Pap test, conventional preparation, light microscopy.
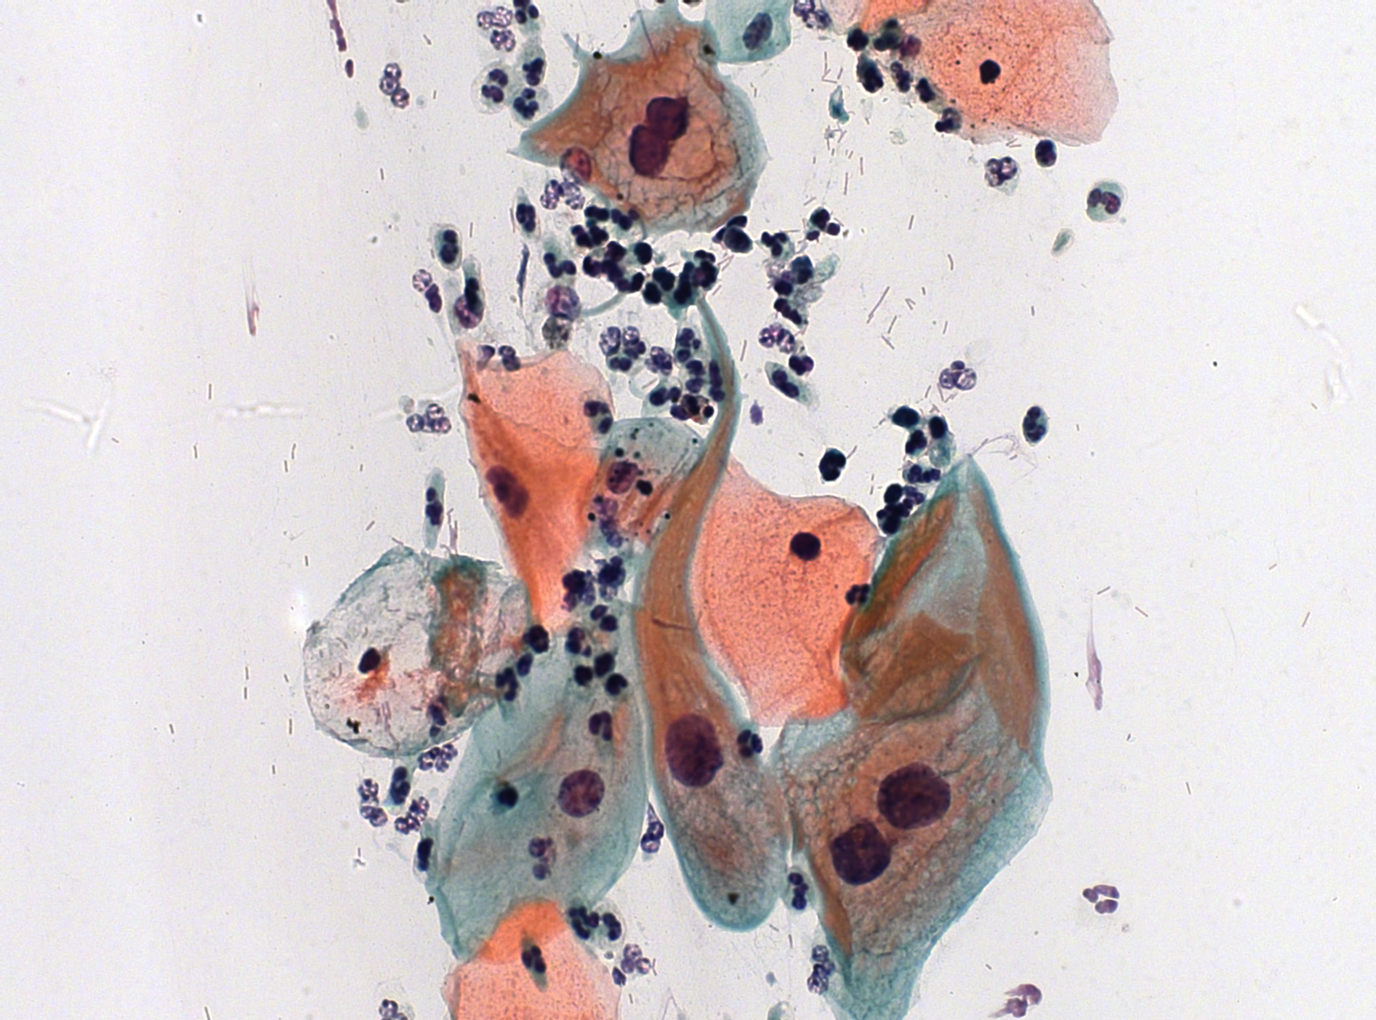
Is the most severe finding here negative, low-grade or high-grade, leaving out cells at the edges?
Low-grade (ASC-US or LSIL).
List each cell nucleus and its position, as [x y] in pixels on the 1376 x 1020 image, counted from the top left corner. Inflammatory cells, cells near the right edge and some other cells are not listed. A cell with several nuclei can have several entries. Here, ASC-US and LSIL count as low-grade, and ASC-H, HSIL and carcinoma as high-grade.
1. NILM: [759 26]
2. NILM: [991 73]
3. Low-grade: [664 114]
4. Low-grade: [648 149]
5. NILM: [620 472]
6. Low-grade: [507 490]
7. NILM: [806 544]
8. NILM: [370 663]
9. Low-grade: [694 749]
10. Low-grade: [583 792]
11. Low-grade: [913 794]
12. Low-grade: [859 848]
Listed nuclei by grade: 7 low-grade and 5 NILM.